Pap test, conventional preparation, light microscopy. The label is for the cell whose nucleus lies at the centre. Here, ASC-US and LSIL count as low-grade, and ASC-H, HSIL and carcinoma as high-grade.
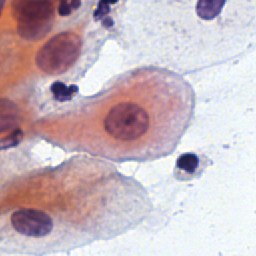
Read as negative (NILM).